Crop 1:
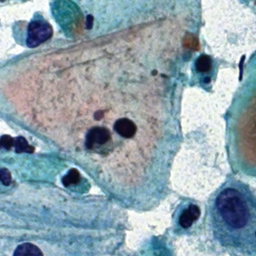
Conventional Pap smear, Papanicolaou stain, 40x objective.
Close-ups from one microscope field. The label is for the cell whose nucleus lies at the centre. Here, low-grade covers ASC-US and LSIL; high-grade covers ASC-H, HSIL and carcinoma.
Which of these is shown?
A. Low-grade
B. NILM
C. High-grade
B. NILM
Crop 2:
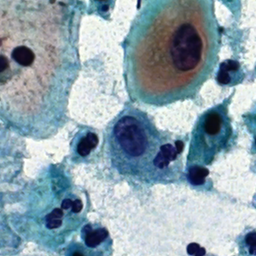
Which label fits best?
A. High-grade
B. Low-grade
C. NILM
A. High-grade
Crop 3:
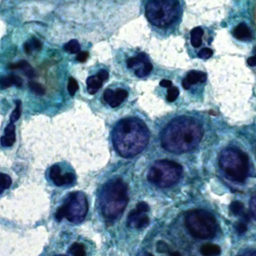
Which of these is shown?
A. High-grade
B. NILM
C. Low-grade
A. High-grade